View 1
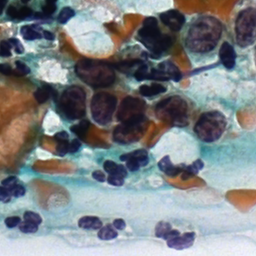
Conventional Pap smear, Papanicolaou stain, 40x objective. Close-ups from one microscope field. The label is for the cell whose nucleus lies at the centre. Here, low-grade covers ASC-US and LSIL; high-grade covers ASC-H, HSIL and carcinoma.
Seen here: high-grade squamous abnormality (ASC-H, HSIL or carcinoma).
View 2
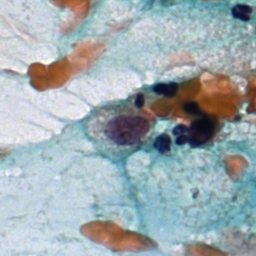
Read as negative for intraepithelial lesion or malignancy (NILM).
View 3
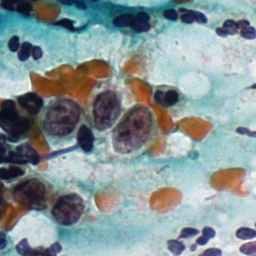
Classified as high-grade squamous abnormality (ASC-H, HSIL or carcinoma).
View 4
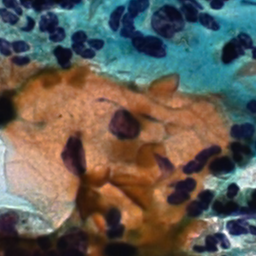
Classified as negative for intraepithelial lesion or malignancy (NILM).
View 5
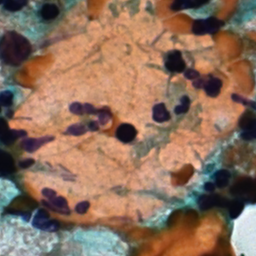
Negative for intraepithelial lesion or malignancy (NILM).